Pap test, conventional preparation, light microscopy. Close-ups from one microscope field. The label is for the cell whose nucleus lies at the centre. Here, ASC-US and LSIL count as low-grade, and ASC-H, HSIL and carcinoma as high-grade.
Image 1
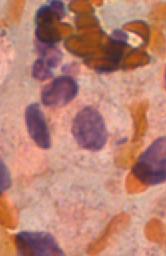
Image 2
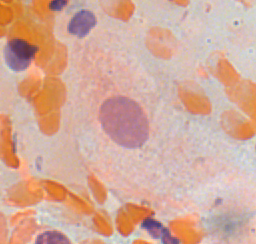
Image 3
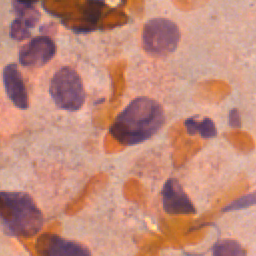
Image 1: negative (NILM)
Image 2: negative (NILM)
Image 3: negative (NILM)